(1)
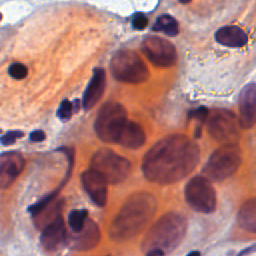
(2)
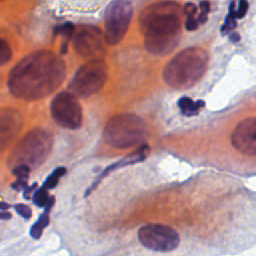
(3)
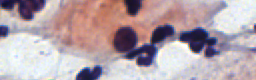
Pap test, conventional preparation, light microscopy.
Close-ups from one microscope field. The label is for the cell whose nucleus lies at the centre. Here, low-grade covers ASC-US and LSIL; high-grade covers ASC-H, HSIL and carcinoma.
Image 1: negative for intraepithelial lesion or malignancy (NILM)
Image 2: negative for intraepithelial lesion or malignancy (NILM)
Image 3: negative for intraepithelial lesion or malignancy (NILM)